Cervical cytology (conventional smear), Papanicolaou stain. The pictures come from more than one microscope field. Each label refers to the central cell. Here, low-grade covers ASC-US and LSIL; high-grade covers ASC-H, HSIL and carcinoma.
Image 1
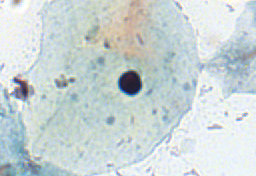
Interpretation: NILM.
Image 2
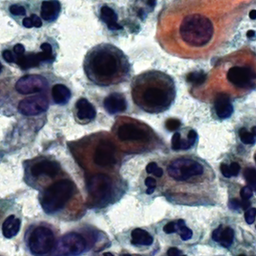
Classified as high-grade.
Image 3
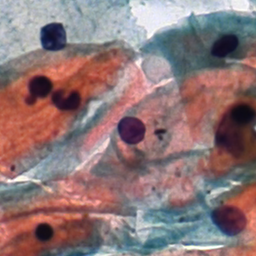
Seen here: NILM.
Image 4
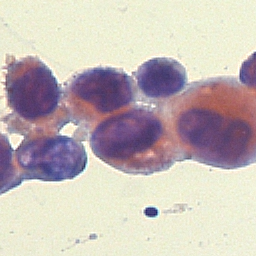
Read as high-grade.
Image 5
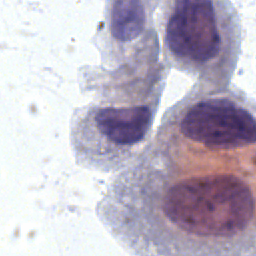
Classified as low-grade (ASC-US or LSIL).
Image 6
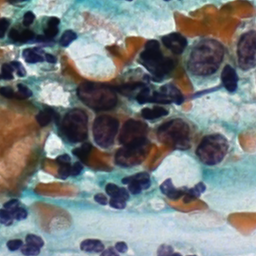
High-grade.